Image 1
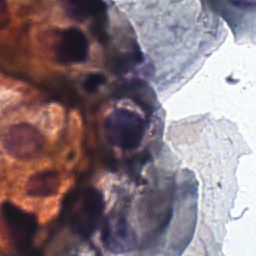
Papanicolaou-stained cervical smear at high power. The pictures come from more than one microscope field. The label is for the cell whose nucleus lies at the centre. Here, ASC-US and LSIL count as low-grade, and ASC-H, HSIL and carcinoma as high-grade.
Grade: low-grade (ASC-US or LSIL)
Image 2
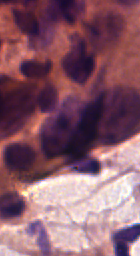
Grade: low-grade (ASC-US or LSIL)
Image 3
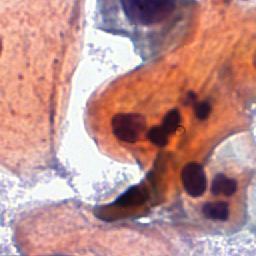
Grade: negative for intraepithelial lesion or malignancy (NILM)
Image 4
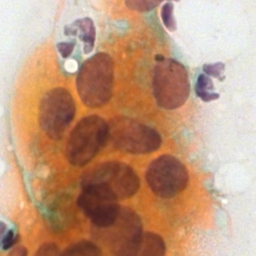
Grade: high-grade range, ASC-H to squamous cell carcinoma
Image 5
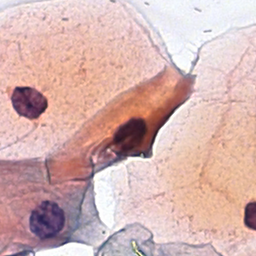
Grade: negative for intraepithelial lesion or malignancy (NILM)
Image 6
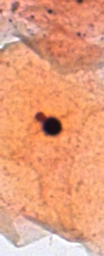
Grade: negative for intraepithelial lesion or malignancy (NILM)
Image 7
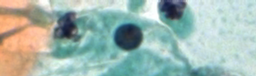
Grade: negative for intraepithelial lesion or malignancy (NILM)
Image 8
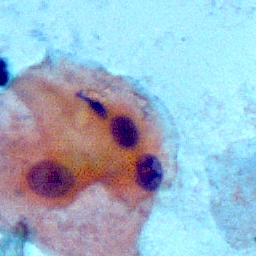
Grade: negative for intraepithelial lesion or malignancy (NILM)